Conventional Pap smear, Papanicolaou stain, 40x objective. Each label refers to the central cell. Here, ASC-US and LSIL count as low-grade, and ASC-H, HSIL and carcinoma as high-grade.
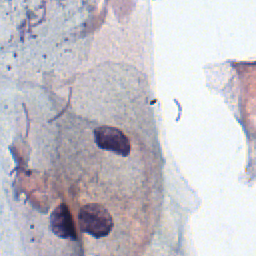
Read as negative (NILM).